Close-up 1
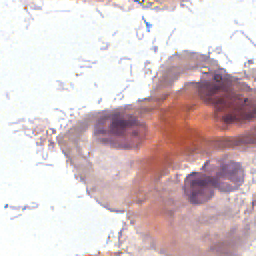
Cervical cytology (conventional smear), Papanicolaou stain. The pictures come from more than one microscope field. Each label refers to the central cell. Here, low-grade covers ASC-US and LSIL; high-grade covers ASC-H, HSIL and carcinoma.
Read as low-grade (ASC-US or LSIL).
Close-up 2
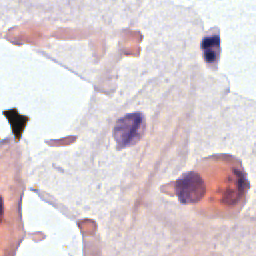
Read as negative (NILM).
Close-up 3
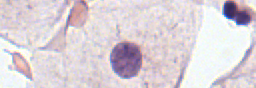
Classified as negative (NILM).
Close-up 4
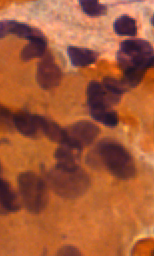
Negative (NILM).
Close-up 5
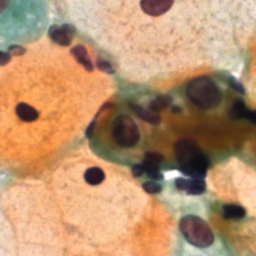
Negative (NILM).